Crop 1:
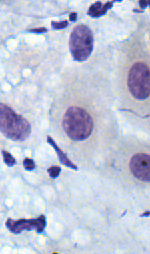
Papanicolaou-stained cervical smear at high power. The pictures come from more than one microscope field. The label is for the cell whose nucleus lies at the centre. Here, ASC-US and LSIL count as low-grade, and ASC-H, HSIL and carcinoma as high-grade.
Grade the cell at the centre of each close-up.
Classified as negative (NILM).
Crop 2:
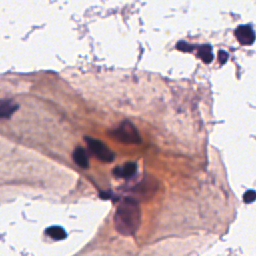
Classified as negative (NILM).
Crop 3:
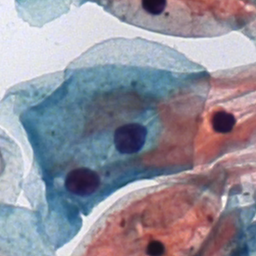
Classified as negative (NILM).
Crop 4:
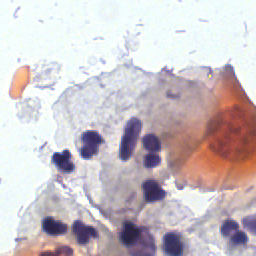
Classified as negative (NILM).
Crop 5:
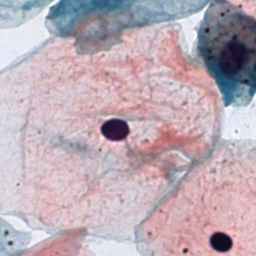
Classified as negative (NILM).
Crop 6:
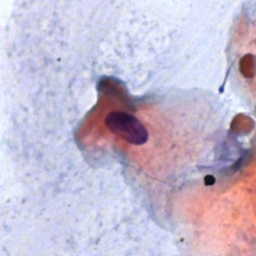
Classified as negative (NILM).
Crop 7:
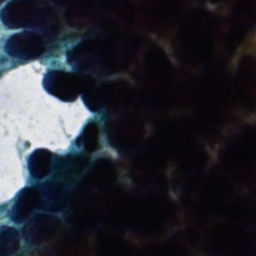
Read as high-grade.
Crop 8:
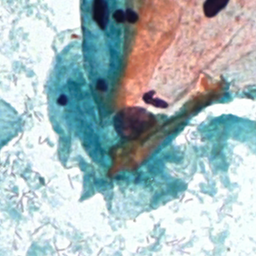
Negative (NILM).